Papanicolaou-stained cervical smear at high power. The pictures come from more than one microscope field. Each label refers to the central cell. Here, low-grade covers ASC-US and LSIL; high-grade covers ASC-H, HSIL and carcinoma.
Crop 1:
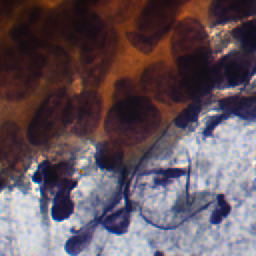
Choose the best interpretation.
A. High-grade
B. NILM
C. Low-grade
A. High-grade
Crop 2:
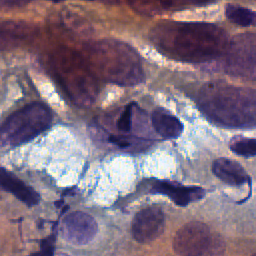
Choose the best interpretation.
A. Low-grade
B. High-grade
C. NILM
B. High-grade